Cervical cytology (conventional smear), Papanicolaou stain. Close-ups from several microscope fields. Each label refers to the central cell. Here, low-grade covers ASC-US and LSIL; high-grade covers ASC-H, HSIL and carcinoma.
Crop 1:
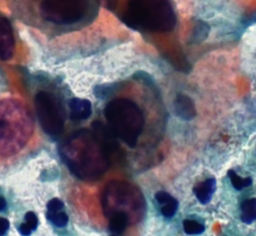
Classified as high-grade (ASC-H or worse).
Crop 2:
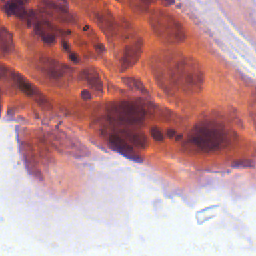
Classified as low-grade (ASC-US or LSIL).
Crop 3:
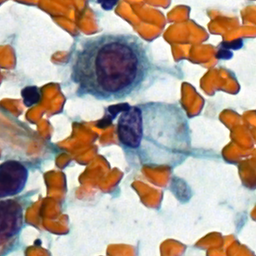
Classified as high-grade (ASC-H or worse).